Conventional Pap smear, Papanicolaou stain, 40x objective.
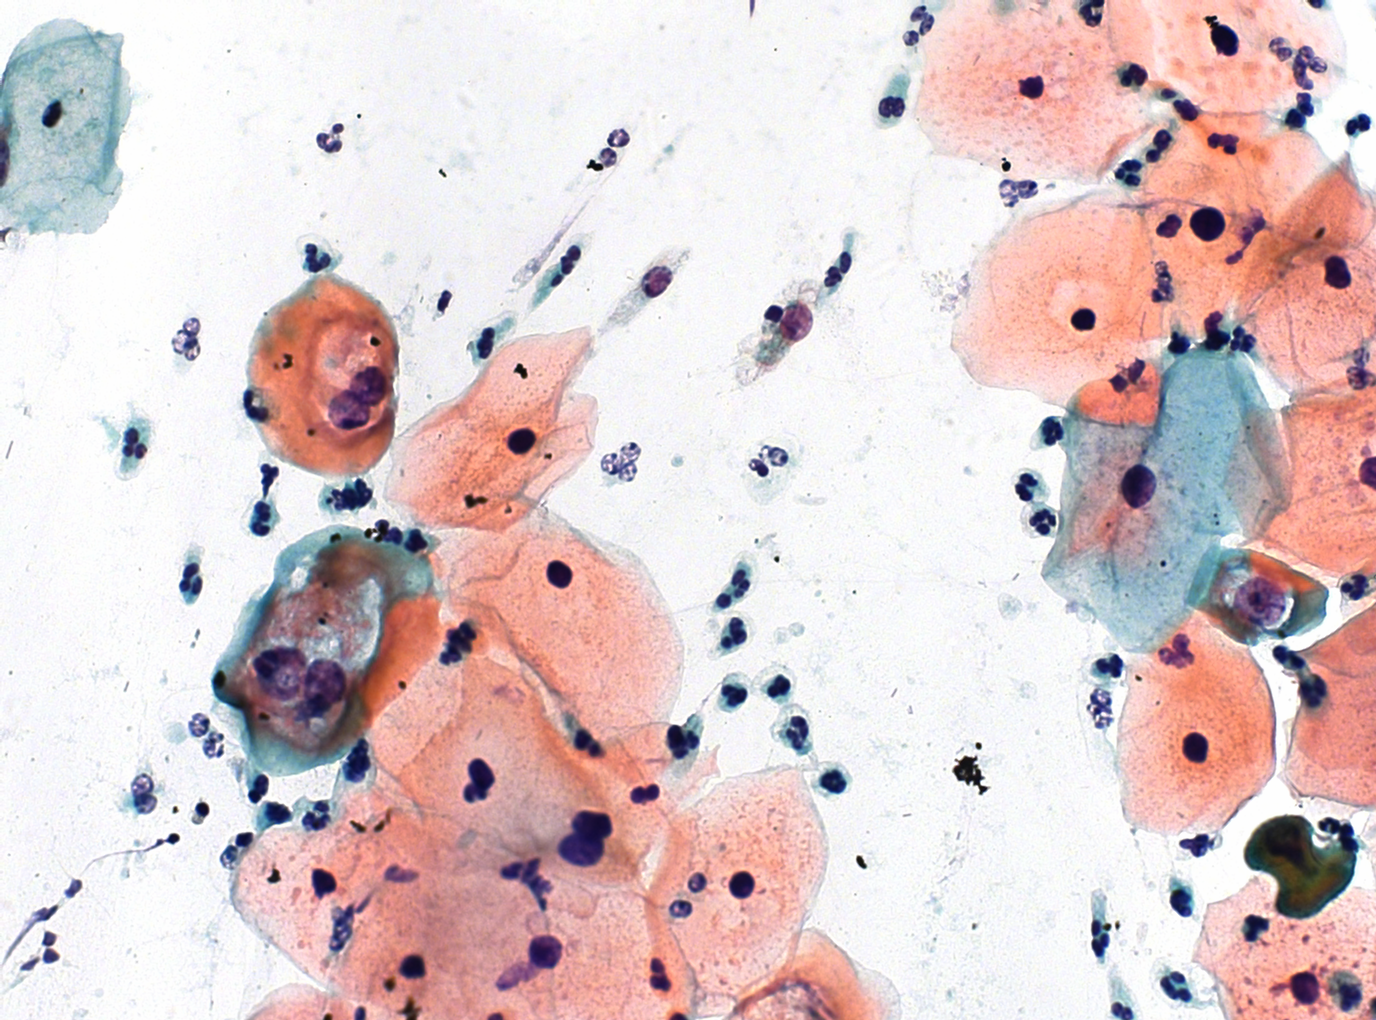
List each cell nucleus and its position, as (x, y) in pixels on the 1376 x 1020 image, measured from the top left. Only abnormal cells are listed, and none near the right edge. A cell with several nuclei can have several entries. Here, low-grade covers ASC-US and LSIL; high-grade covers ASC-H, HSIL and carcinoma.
Low-grade (ASC-US or LSIL): (1225, 40); (1209, 223); (372, 382); (351, 407); (1261, 604); (282, 669); (330, 682); (592, 822); (584, 848)
Most severe finding listed: low-grade range, ASC-US to LSIL.